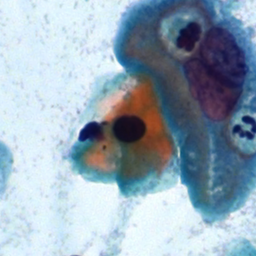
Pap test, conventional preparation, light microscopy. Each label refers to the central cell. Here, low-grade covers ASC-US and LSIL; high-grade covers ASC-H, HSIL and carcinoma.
Classified as NILM.